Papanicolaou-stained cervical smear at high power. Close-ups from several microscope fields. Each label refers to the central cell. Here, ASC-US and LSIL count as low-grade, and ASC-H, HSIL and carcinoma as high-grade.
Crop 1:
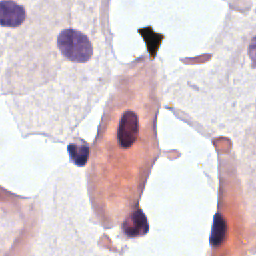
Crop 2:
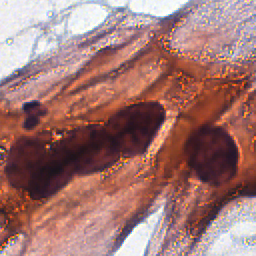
{"crop_1": "NILM", "crop_2": "low-grade"}